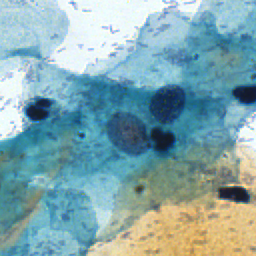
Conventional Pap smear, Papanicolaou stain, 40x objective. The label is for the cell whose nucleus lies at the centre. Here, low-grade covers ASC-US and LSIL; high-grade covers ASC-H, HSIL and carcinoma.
{"grade": "NILM"}